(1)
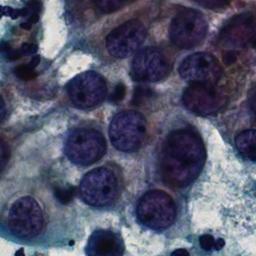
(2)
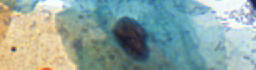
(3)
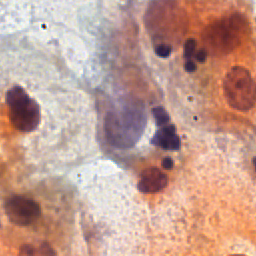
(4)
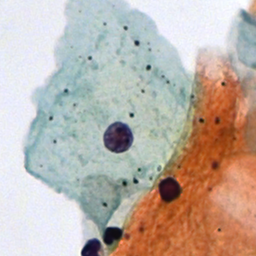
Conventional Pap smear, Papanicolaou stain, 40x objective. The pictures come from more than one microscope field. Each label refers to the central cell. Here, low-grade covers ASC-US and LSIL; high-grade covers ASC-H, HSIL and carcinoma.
Image 1: high-grade squamous abnormality (ASC-H, HSIL or carcinoma)
Image 2: negative for intraepithelial lesion or malignancy (NILM)
Image 3: negative for intraepithelial lesion or malignancy (NILM)
Image 4: negative for intraepithelial lesion or malignancy (NILM)